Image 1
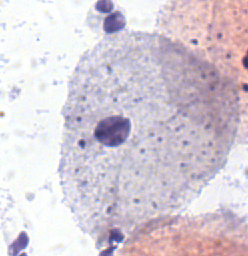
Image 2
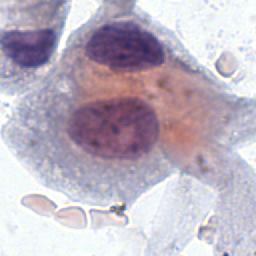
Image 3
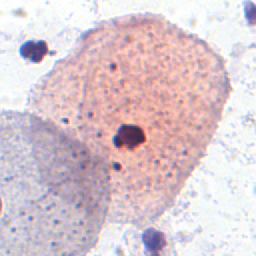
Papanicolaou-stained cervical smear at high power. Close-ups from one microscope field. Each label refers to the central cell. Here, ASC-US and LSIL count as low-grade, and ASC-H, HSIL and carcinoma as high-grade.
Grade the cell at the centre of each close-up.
Image 1: negative for intraepithelial lesion or malignancy (NILM)
Image 2: low-grade range, ASC-US to LSIL
Image 3: negative for intraepithelial lesion or malignancy (NILM)